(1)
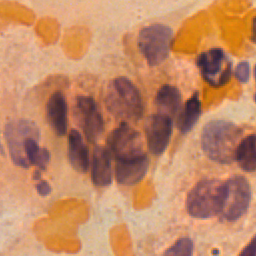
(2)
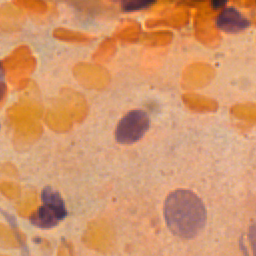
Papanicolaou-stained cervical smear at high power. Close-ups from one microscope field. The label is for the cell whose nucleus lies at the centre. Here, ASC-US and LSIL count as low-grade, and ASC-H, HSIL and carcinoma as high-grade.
{"image_1": "NILM", "image_2": "NILM"}